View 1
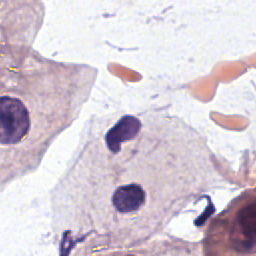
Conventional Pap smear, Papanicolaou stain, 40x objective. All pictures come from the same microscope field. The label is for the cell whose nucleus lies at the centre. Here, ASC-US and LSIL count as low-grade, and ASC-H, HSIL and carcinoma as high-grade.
{"grade": "NILM"}
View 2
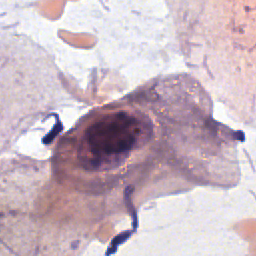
{"grade": "low-grade"}
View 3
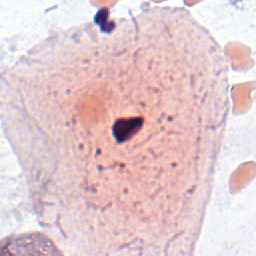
{"grade": "NILM"}
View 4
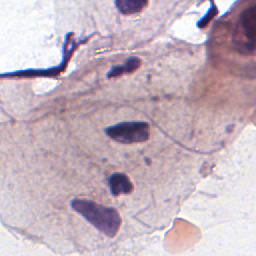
{"grade": "NILM"}